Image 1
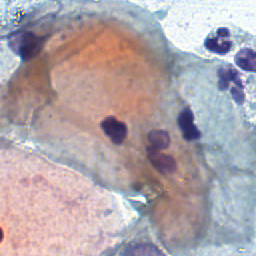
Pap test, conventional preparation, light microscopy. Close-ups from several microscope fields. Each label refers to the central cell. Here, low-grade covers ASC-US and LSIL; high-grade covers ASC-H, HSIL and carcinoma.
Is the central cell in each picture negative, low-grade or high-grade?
Read as negative (NILM).
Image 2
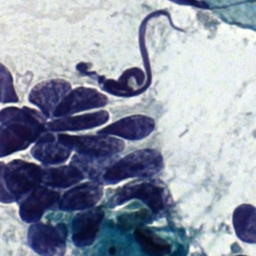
Seen here: high-grade range, ASC-H to squamous cell carcinoma.